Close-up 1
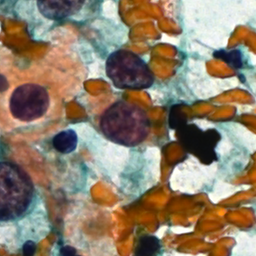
Conventional Pap smear, Papanicolaou stain, 40x objective.
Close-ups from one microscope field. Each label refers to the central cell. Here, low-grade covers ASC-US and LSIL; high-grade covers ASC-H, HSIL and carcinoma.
Interpretation: high-grade (ASC-H or worse).
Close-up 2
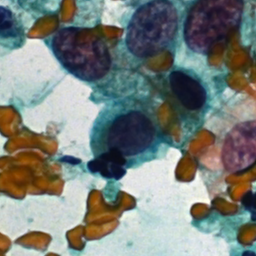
Read as high-grade (ASC-H or worse).